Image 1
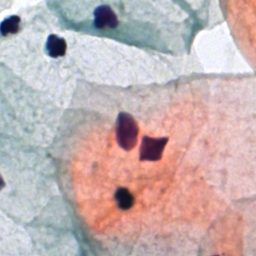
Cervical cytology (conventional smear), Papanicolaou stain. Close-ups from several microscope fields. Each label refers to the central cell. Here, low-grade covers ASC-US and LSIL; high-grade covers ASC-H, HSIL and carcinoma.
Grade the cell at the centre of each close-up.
Seen here: negative (NILM).
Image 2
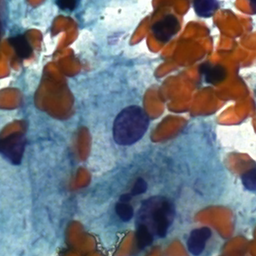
Classified as negative (NILM).
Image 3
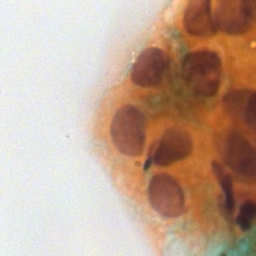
High-grade.
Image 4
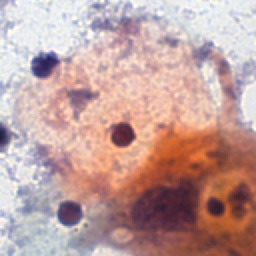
Negative (NILM).
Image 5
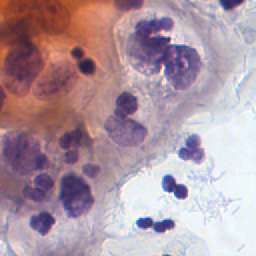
Classified as low-grade range, ASC-US to LSIL.
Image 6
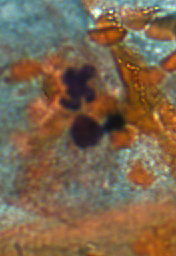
Negative (NILM).